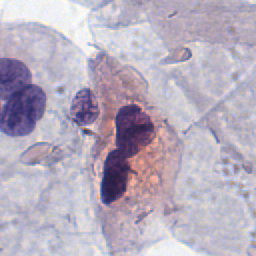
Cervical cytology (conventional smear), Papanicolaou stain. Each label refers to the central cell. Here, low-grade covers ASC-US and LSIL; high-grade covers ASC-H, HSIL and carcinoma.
Interpretation: low-grade.